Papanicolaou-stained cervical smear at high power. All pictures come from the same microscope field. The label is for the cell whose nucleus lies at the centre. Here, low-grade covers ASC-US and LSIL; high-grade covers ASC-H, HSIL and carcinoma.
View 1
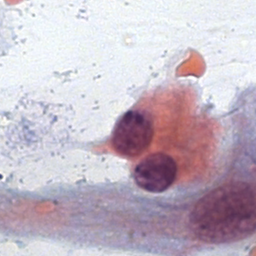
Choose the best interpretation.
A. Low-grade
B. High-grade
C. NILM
C. NILM
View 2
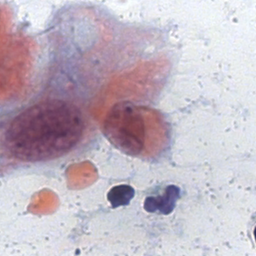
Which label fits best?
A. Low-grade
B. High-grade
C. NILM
C. NILM